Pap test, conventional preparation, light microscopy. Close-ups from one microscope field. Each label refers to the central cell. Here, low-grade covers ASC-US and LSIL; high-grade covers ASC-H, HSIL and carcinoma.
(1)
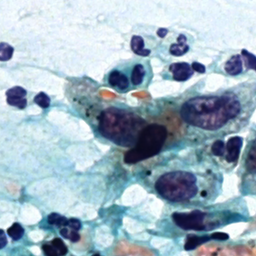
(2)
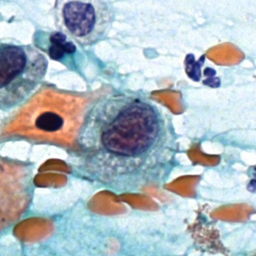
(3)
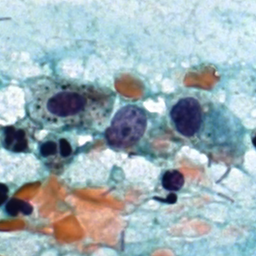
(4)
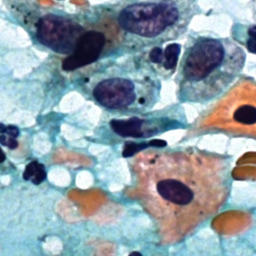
{"image_1": "high-grade", "image_2": "high-grade", "image_3": "high-grade", "image_4": "high-grade"}